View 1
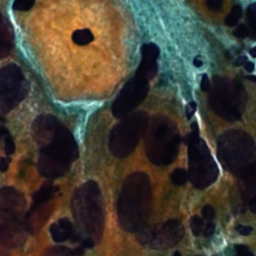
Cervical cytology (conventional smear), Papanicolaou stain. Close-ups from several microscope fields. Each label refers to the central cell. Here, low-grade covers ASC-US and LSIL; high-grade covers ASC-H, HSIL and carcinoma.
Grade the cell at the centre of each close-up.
Read as high-grade squamous abnormality (ASC-H, HSIL or carcinoma).
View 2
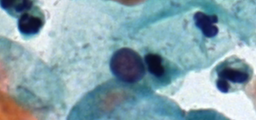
Read as NILM.
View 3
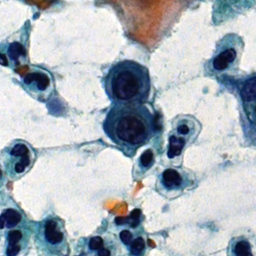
Read as high-grade squamous abnormality (ASC-H, HSIL or carcinoma).
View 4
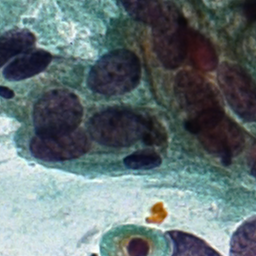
Seen here: high-grade squamous abnormality (ASC-H, HSIL or carcinoma).
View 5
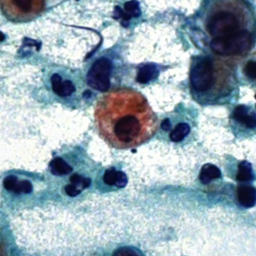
Interpretation: high-grade squamous abnormality (ASC-H, HSIL or carcinoma).